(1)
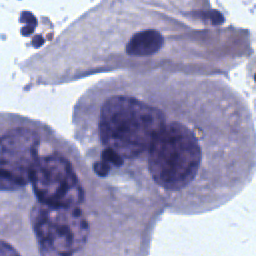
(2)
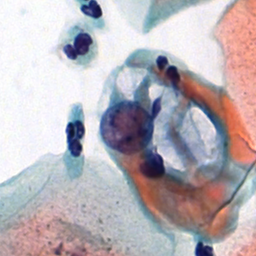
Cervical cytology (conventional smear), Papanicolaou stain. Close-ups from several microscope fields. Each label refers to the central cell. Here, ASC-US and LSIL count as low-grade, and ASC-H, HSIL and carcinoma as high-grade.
{"image_1": "low-grade", "image_2": "low-grade"}